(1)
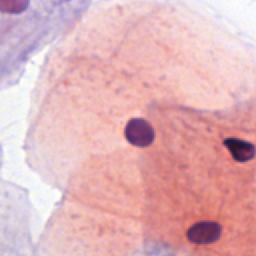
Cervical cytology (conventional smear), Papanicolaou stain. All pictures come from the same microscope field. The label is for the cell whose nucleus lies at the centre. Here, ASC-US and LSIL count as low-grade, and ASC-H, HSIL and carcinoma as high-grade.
Classified as NILM.
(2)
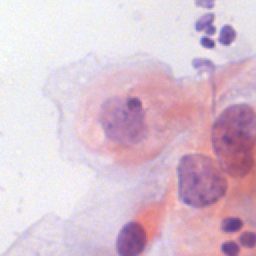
Interpretation: atypical or low-grade squamous change (ASC-US or LSIL).